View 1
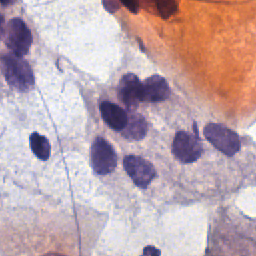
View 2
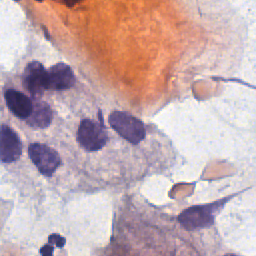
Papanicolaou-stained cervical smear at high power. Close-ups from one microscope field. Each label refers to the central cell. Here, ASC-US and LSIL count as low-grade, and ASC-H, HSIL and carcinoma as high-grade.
View 1: NILM
View 2: NILM